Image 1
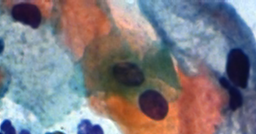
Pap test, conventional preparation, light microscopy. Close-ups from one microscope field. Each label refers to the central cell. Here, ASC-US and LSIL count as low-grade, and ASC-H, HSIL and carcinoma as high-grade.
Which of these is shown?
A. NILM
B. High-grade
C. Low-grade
A. NILM
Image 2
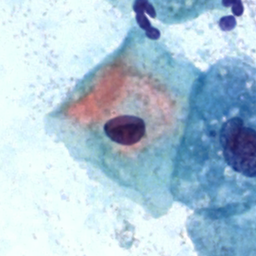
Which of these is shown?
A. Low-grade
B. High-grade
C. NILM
C. NILM
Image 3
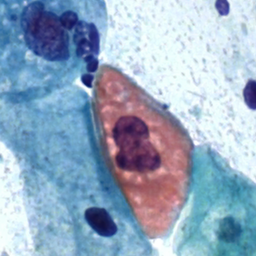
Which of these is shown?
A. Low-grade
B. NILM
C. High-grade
A. Low-grade